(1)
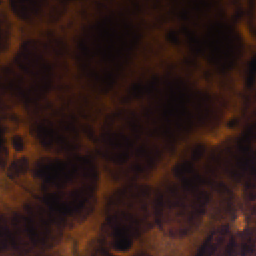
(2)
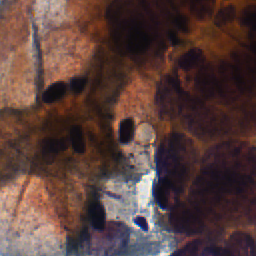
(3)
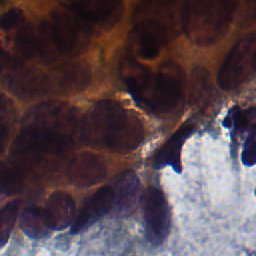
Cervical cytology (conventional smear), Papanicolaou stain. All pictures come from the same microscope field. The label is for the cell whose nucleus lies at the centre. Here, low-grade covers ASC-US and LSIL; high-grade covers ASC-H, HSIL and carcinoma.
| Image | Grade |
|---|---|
| 1 | high-grade (ASC-H or worse) |
| 2 | negative (NILM) |
| 3 | high-grade (ASC-H or worse) |